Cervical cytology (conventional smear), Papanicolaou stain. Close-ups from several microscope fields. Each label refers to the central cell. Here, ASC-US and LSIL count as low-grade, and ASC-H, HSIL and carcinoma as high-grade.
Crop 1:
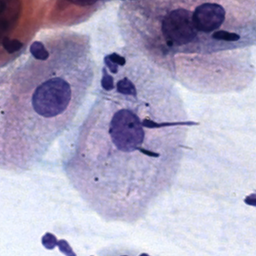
{"grade": "NILM"}
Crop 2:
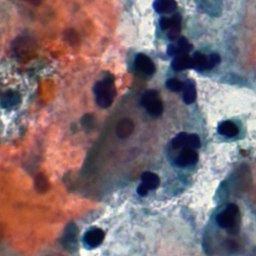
{"grade": "NILM"}
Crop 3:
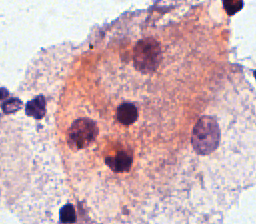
{"grade": "NILM"}
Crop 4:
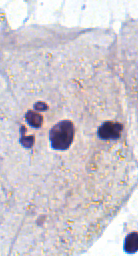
{"grade": "NILM"}
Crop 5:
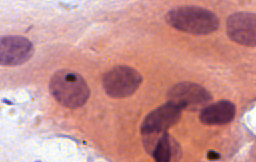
{"grade": "NILM"}